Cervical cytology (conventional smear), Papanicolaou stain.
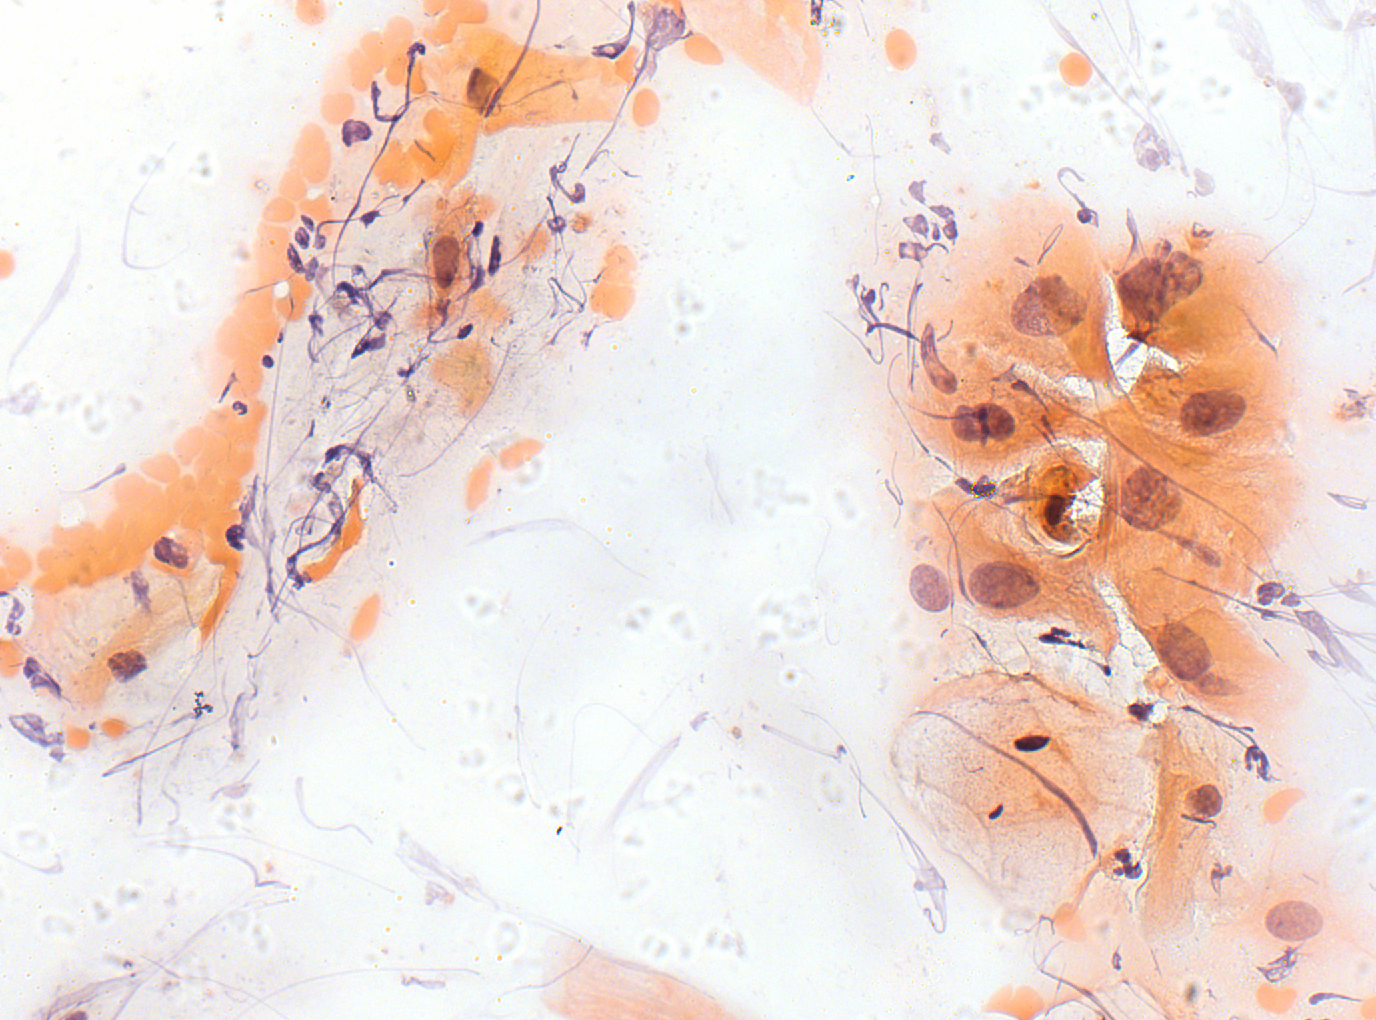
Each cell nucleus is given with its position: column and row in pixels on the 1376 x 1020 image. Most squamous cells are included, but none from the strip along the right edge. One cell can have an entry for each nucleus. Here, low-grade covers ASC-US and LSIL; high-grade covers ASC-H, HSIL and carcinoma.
Low-grade: column 1165, row 284; column 1055, row 314; column 937, row 360; column 1214, row 414; column 968, row 425; column 999, row 426; column 1145, row 491; column 1009, row 579; column 927, row 582; column 1189, row 640
Negative (NILM): column 493, row 88; column 447, row 262; column 1059, row 506; column 172, row 557; column 135, row 658; column 1027, row 734; column 1207, row 795
Most severe finding listed: low-grade (ASC-US or LSIL).